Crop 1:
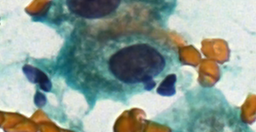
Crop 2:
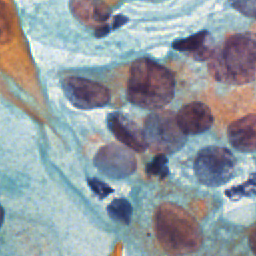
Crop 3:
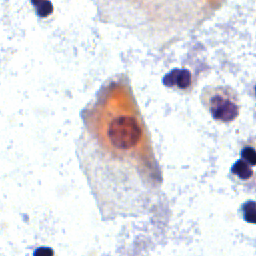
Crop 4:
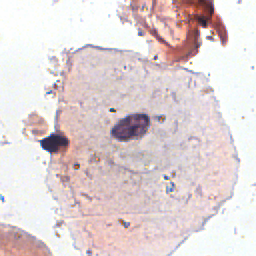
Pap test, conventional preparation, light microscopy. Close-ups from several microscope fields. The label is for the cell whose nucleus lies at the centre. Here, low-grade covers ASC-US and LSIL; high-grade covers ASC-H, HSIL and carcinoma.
Crop 1: high-grade
Crop 2: high-grade
Crop 3: negative for intraepithelial lesion or malignancy (NILM)
Crop 4: negative for intraepithelial lesion or malignancy (NILM)